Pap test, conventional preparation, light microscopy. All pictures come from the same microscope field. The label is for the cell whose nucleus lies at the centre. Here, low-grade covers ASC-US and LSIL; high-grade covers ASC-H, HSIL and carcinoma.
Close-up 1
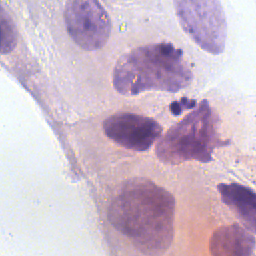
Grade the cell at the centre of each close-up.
Seen here: atypical or low-grade squamous change (ASC-US or LSIL).
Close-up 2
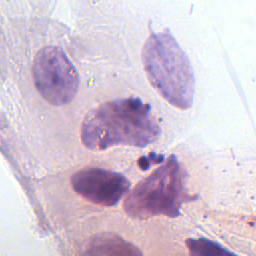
Seen here: atypical or low-grade squamous change (ASC-US or LSIL).